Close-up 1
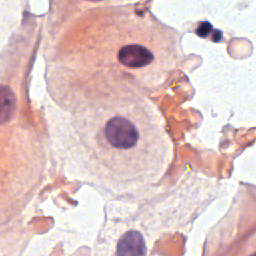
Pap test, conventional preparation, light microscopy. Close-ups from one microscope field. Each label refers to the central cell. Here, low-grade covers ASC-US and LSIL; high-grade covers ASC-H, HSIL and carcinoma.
NILM.
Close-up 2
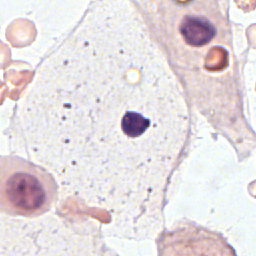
Seen here: NILM.
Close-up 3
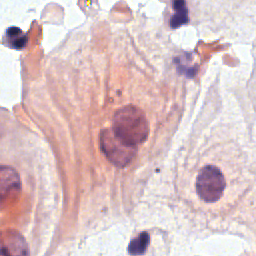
Seen here: low-grade (ASC-US or LSIL).